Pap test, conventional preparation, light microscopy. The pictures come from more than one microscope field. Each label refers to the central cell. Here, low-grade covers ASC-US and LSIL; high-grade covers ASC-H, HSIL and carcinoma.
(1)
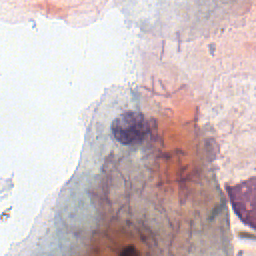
Read as negative for intraepithelial lesion or malignancy (NILM).
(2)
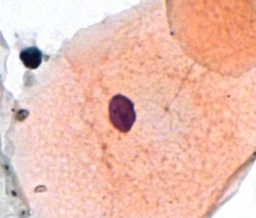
Negative for intraepithelial lesion or malignancy (NILM).
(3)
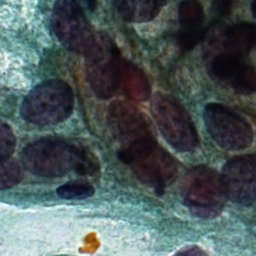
Interpretation: high-grade (ASC-H or worse).
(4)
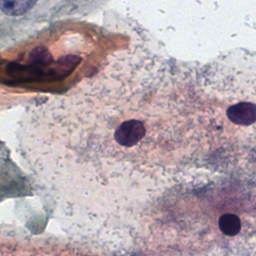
Negative for intraepithelial lesion or malignancy (NILM).
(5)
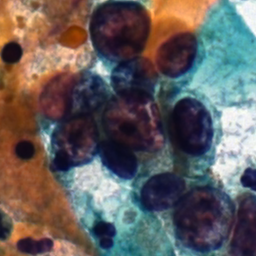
High-grade (ASC-H or worse).
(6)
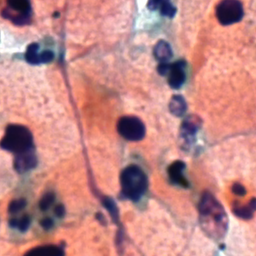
Negative for intraepithelial lesion or malignancy (NILM).